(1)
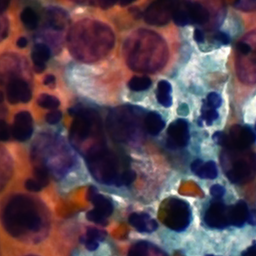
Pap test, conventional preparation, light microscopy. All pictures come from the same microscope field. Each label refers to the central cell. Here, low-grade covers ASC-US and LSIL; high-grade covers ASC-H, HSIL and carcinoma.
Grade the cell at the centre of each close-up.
Seen here: high-grade (ASC-H or worse).
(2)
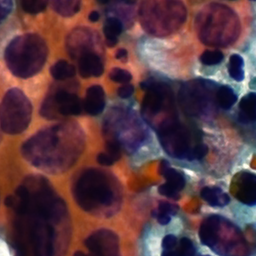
High-grade (ASC-H or worse).
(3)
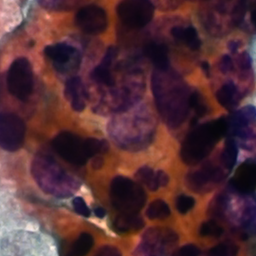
High-grade (ASC-H or worse).
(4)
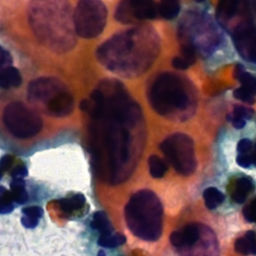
Seen here: high-grade (ASC-H or worse).
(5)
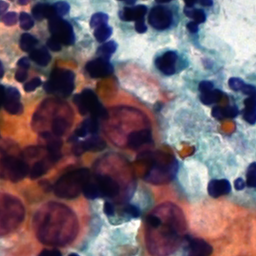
Seen here: high-grade (ASC-H or worse).
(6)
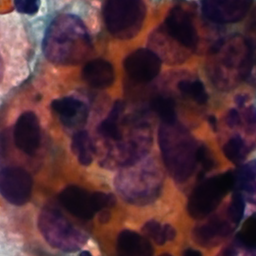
Read as high-grade (ASC-H or worse).
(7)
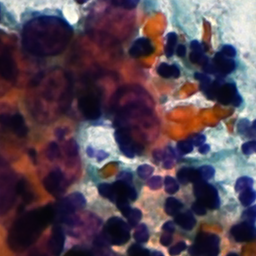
Interpretation: high-grade (ASC-H or worse).
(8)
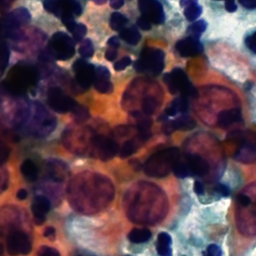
Seen here: high-grade (ASC-H or worse).